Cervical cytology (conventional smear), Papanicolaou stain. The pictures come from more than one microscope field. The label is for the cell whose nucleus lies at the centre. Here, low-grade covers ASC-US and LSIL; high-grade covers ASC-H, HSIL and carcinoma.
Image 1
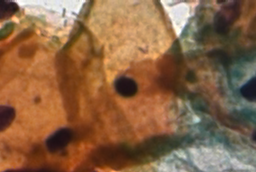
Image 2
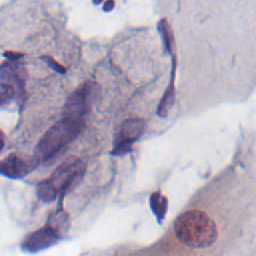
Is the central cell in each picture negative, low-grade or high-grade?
Image 1: negative for intraepithelial lesion or malignancy (NILM)
Image 2: negative for intraepithelial lesion or malignancy (NILM)